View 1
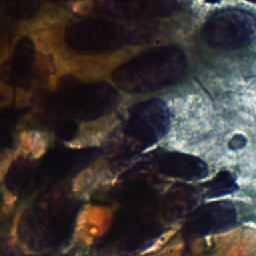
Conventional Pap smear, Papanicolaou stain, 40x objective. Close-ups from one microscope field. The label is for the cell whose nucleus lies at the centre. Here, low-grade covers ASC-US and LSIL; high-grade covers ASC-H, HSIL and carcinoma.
{"grade": "high-grade"}
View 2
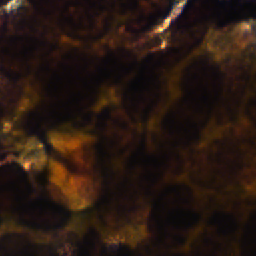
{"grade": "high-grade"}
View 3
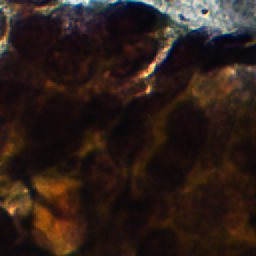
{"grade": "high-grade"}
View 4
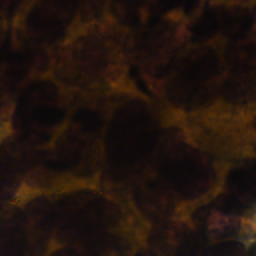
{"grade": "high-grade"}
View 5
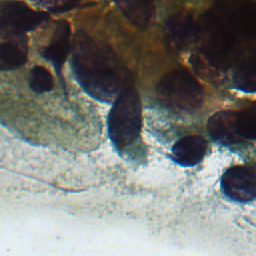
{"grade": "high-grade"}